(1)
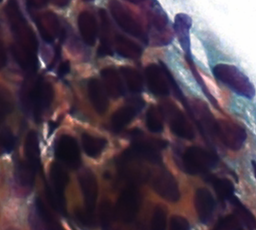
Cervical cytology (conventional smear), Papanicolaou stain.
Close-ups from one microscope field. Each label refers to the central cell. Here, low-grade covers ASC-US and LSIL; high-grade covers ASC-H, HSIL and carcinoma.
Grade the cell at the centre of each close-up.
Classified as high-grade squamous abnormality (ASC-H, HSIL or carcinoma).
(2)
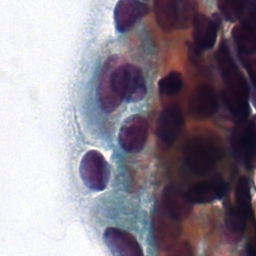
Seen here: high-grade squamous abnormality (ASC-H, HSIL or carcinoma).